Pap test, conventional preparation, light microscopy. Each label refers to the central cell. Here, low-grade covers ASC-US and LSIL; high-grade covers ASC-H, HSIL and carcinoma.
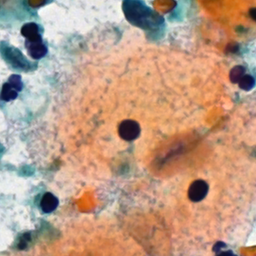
Read as NILM.